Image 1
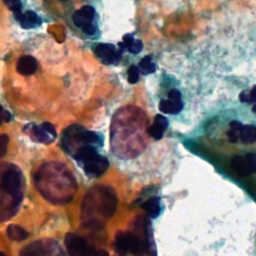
Cervical cytology (conventional smear), Papanicolaou stain.
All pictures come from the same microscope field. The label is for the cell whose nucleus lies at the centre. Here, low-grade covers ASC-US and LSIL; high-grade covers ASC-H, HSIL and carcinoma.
Grade: high-grade
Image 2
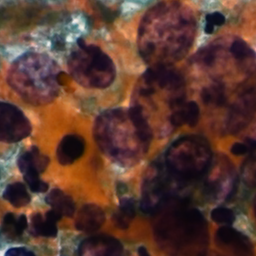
Grade: high-grade
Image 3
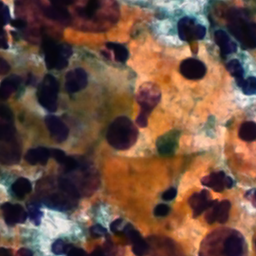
Grade: high-grade
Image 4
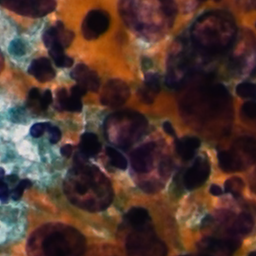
Grade: high-grade